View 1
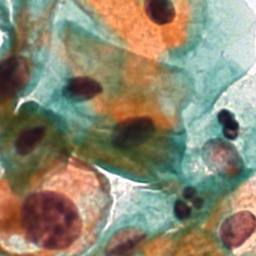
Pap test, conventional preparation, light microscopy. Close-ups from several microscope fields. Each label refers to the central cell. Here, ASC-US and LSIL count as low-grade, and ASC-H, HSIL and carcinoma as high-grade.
Grade: NILM
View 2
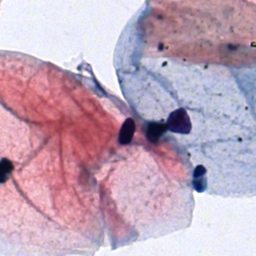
Grade: NILM
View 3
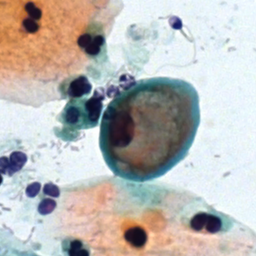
Grade: NILM
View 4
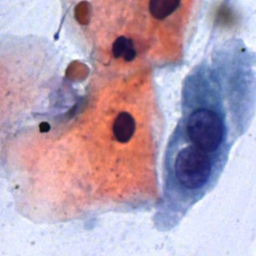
Grade: NILM
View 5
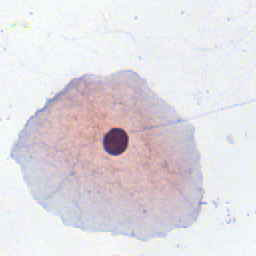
Grade: NILM
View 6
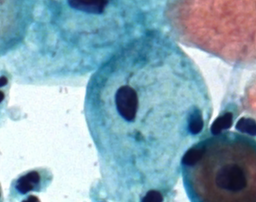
Grade: NILM
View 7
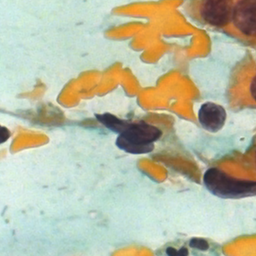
Grade: high-grade (ASC-H or worse)
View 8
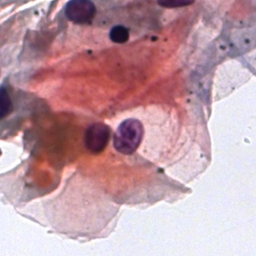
Grade: NILM